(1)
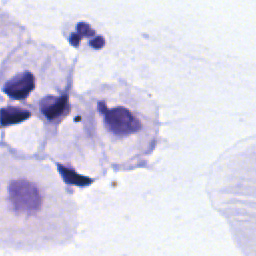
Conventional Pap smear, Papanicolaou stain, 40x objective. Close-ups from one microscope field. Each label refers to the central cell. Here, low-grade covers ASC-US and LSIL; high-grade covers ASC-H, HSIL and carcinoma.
Read as NILM.
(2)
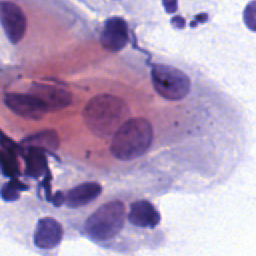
Seen here: NILM.
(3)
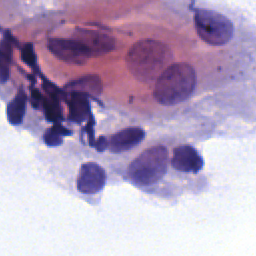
Read as NILM.